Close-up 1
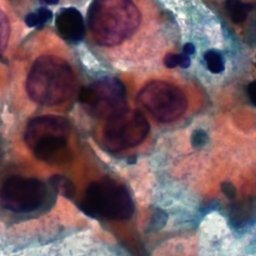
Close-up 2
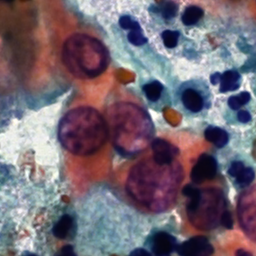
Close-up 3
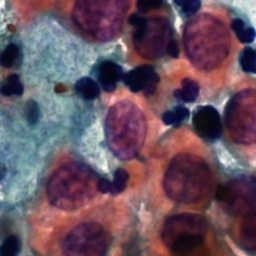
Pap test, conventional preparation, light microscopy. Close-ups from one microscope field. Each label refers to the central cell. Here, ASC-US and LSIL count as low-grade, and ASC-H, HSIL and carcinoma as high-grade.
Close-up 1: high-grade (ASC-H or worse)
Close-up 2: high-grade (ASC-H or worse)
Close-up 3: high-grade (ASC-H or worse)